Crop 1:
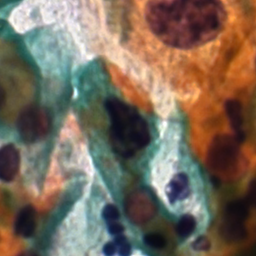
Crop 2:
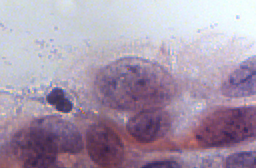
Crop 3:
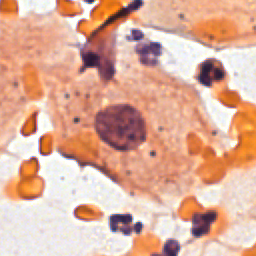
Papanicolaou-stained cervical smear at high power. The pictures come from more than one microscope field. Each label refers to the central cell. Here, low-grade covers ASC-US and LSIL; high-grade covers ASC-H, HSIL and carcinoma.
Crop 1: low-grade
Crop 2: high-grade (ASC-H or worse)
Crop 3: low-grade